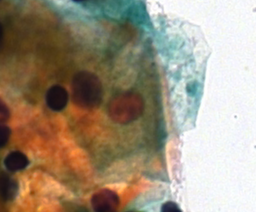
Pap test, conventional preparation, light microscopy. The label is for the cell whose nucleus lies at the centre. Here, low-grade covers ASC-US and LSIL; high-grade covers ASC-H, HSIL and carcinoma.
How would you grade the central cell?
Interpretation: negative (NILM).